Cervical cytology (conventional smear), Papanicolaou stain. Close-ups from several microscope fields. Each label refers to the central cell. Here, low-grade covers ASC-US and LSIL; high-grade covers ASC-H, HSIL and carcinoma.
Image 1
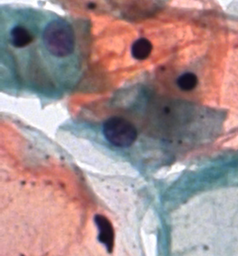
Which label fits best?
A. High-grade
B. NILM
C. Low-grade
B. NILM
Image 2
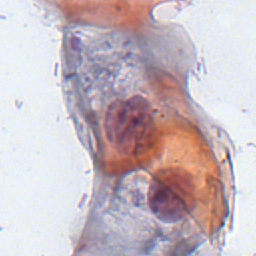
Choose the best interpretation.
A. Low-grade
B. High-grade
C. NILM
A. Low-grade